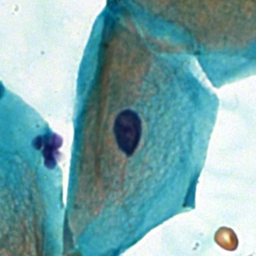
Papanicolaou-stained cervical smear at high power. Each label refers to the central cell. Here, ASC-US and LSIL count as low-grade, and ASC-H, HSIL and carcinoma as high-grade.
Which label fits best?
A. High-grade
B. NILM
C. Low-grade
B. NILM